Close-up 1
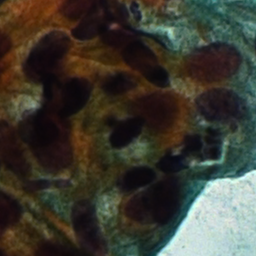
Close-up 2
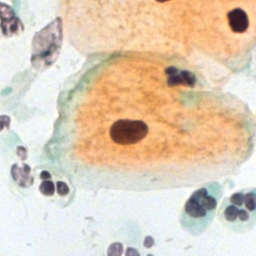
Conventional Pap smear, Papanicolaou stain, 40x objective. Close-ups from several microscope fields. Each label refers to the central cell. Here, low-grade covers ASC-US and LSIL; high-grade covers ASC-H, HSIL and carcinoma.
Close-up 1: high-grade squamous abnormality (ASC-H, HSIL or carcinoma)
Close-up 2: NILM